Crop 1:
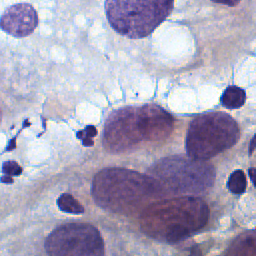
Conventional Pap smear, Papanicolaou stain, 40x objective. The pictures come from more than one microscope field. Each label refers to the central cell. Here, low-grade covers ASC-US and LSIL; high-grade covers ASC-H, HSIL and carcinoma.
Classified as high-grade.
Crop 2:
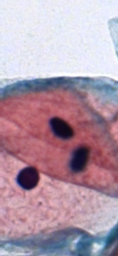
Interpretation: negative (NILM).
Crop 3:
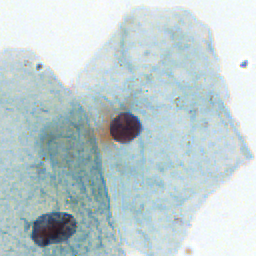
Read as negative (NILM).